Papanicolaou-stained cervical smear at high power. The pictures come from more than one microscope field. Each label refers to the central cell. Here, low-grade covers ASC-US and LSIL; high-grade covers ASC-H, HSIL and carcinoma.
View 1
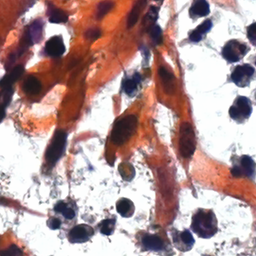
Classified as high-grade range, ASC-H to squamous cell carcinoma.
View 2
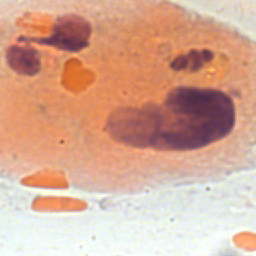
Interpretation: low-grade (ASC-US or LSIL).
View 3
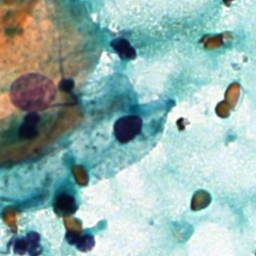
Negative for intraepithelial lesion or malignancy (NILM).
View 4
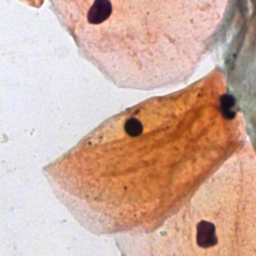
Read as negative for intraepithelial lesion or malignancy (NILM).
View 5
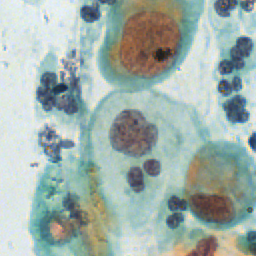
Classified as negative for intraepithelial lesion or malignancy (NILM).
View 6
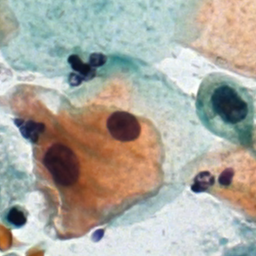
Read as negative for intraepithelial lesion or malignancy (NILM).